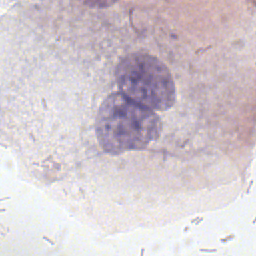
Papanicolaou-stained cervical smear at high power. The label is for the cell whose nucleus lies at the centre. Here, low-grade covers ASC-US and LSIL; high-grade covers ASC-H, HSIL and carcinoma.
Read as low-grade range, ASC-US to LSIL.